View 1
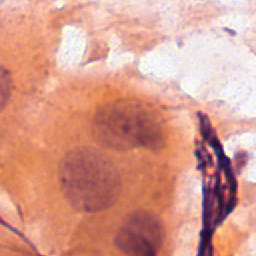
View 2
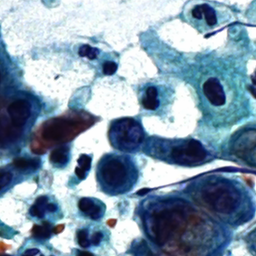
Cervical cytology (conventional smear), Papanicolaou stain.
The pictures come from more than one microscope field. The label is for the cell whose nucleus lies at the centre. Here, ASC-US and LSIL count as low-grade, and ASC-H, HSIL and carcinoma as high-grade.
{"view_1": "low-grade", "view_2": "high-grade"}